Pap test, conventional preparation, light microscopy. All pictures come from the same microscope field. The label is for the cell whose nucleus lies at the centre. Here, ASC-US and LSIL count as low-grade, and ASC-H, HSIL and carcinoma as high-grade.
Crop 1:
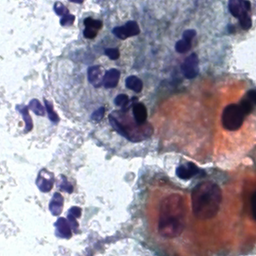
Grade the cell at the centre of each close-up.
Classified as NILM.
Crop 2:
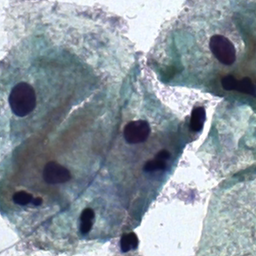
Interpretation: NILM.